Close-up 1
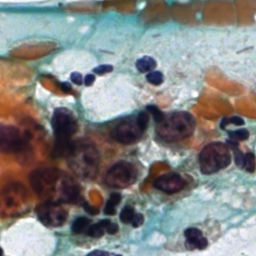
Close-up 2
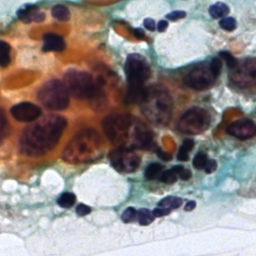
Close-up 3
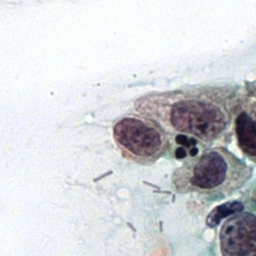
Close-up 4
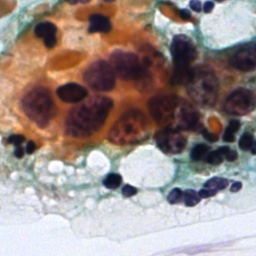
Conventional Pap smear, Papanicolaou stain, 40x objective.
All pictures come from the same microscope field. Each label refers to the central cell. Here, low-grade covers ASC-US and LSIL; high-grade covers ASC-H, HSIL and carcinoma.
{"close-up_1": "high-grade", "close-up_2": "high-grade", "close-up_3": "high-grade", "close-up_4": "high-grade"}